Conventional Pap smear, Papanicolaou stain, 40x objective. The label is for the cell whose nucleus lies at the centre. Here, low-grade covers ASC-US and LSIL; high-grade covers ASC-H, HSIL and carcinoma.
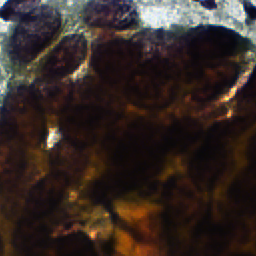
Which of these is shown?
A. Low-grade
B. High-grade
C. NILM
B. High-grade